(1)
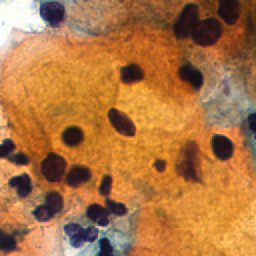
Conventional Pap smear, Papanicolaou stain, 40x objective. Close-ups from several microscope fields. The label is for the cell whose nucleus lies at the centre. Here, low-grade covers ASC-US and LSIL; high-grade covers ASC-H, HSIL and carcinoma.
Grade: negative for intraepithelial lesion or malignancy (NILM)
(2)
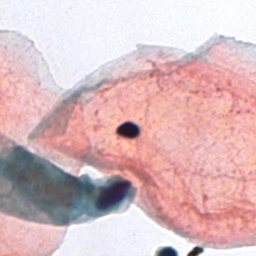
Grade: negative for intraepithelial lesion or malignancy (NILM)
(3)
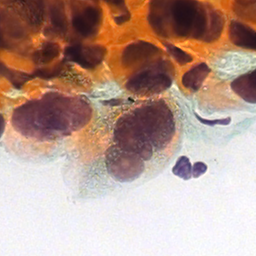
Grade: high-grade
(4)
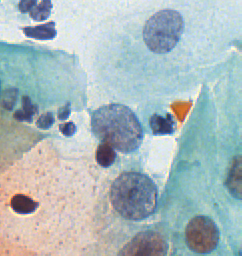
Grade: atypical or low-grade squamous change (ASC-US or LSIL)